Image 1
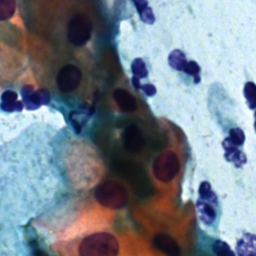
Cervical cytology (conventional smear), Papanicolaou stain.
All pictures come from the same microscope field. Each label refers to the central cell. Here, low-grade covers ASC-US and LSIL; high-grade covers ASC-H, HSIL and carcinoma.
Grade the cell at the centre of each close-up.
Classified as NILM.
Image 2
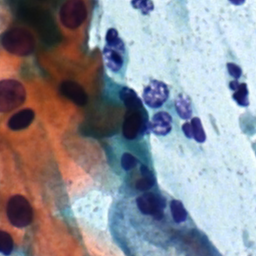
Interpretation: NILM.
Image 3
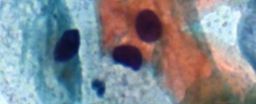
NILM.
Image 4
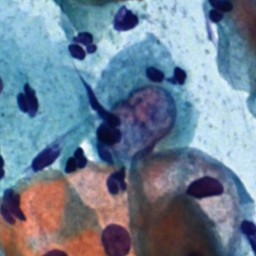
Interpretation: low-grade (ASC-US or LSIL).